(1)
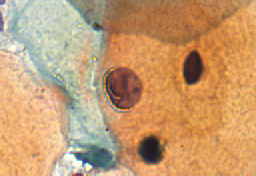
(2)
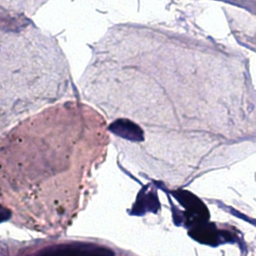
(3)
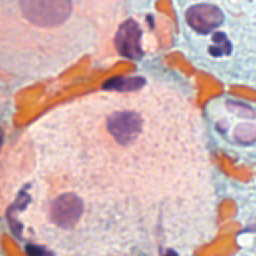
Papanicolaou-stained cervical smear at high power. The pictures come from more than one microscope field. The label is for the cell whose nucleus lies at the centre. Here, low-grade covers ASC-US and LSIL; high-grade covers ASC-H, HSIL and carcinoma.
Image 1: negative for intraepithelial lesion or malignancy (NILM)
Image 2: negative for intraepithelial lesion or malignancy (NILM)
Image 3: negative for intraepithelial lesion or malignancy (NILM)